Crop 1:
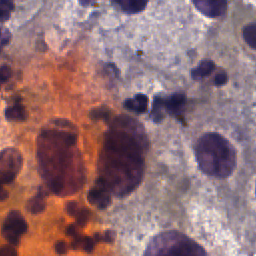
Pap test, conventional preparation, light microscopy.
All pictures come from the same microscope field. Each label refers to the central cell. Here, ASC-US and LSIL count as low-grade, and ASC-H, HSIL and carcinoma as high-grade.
Grade: low-grade range, ASC-US to LSIL
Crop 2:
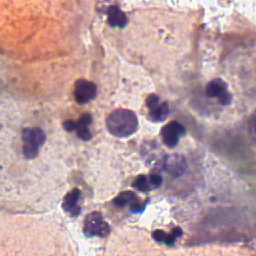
Grade: negative (NILM)
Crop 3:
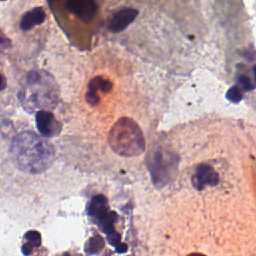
Grade: negative (NILM)
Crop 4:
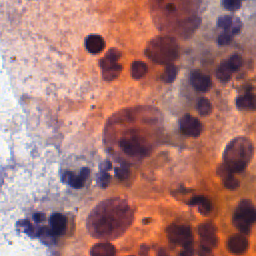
Grade: low-grade range, ASC-US to LSIL
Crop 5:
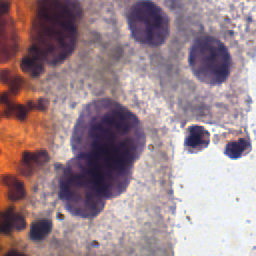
Grade: low-grade range, ASC-US to LSIL